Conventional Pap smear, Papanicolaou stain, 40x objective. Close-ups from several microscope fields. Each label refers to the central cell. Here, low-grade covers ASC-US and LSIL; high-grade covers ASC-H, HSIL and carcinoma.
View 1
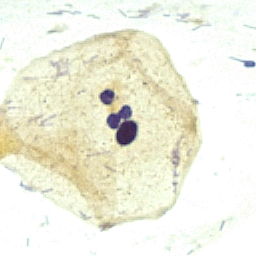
Grade: negative for intraepithelial lesion or malignancy (NILM)
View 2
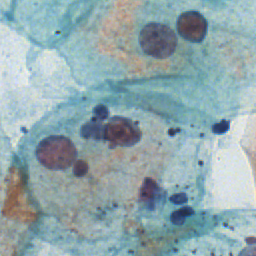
Grade: negative for intraepithelial lesion or malignancy (NILM)